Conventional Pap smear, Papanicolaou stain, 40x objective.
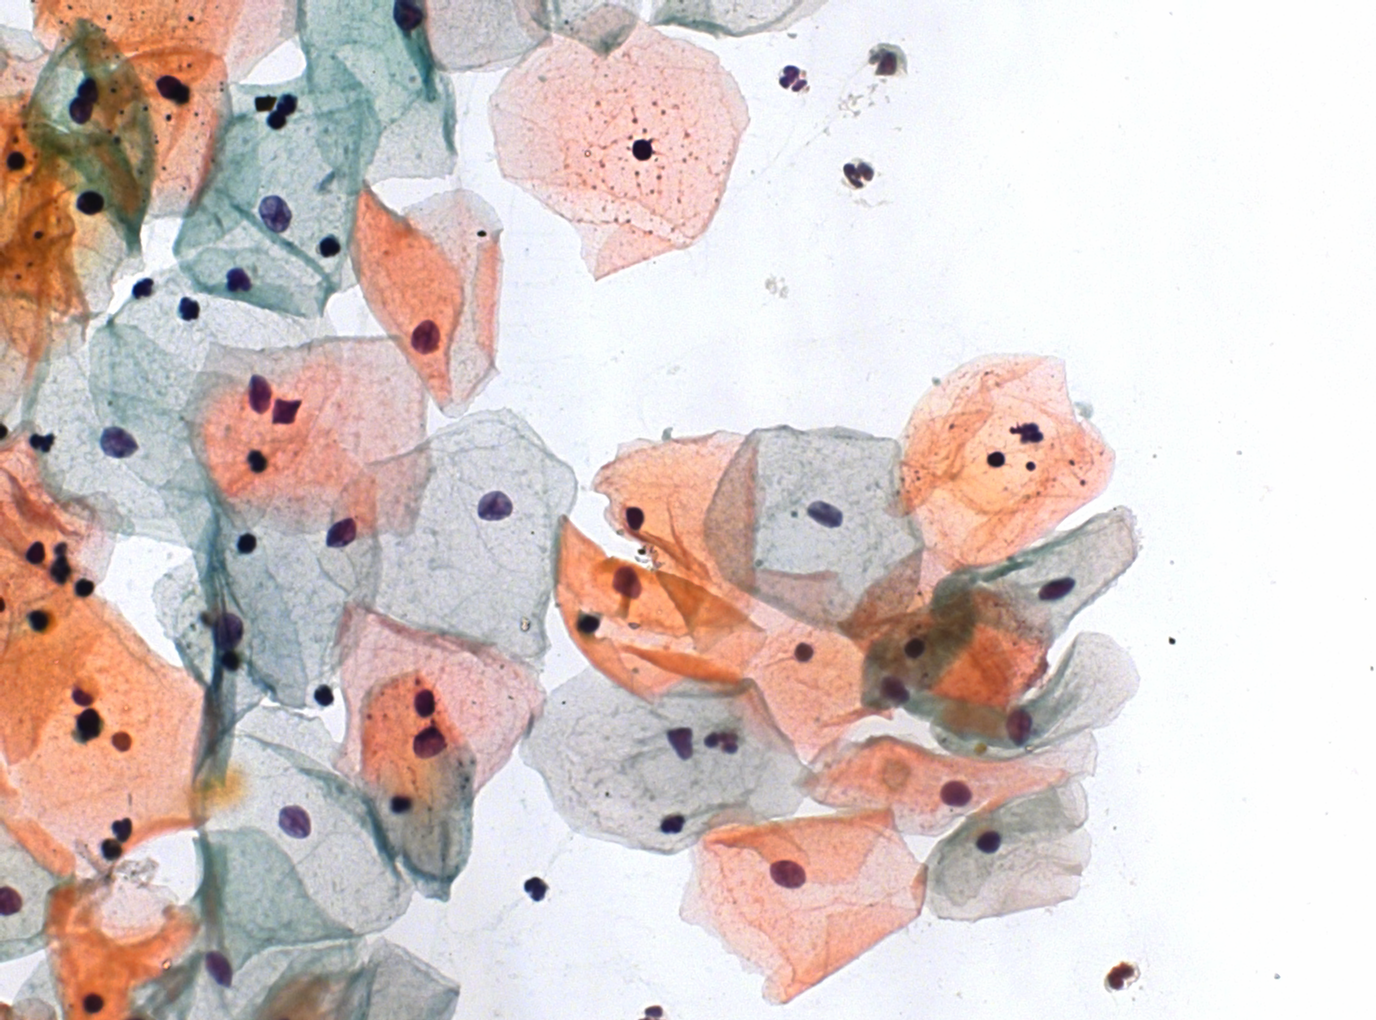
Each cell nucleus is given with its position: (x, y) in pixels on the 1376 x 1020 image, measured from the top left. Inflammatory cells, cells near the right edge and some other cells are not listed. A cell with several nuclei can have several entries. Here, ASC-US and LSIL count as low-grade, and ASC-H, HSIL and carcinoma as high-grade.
- (408, 13): NILM
- (168, 86): NILM
- (80, 109): NILM
- (279, 121): NILM
- (643, 151): NILM
- (16, 158): NILM
- (93, 201): NILM
- (279, 215): NILM
- (428, 339): NILM
- (261, 391): NILM
- (287, 411): NILM
- (121, 436): NILM
- (995, 458): NILM
- (496, 505): NILM
- (830, 508): NILM
- (633, 511): NILM
- (342, 533): NILM
- (249, 541): NILM
- (629, 582): NILM
- (1063, 589): NILM
- (231, 630): NILM
- (913, 649): NILM
- (805, 656): NILM
- (427, 696): NILM
- (1019, 726): NILM
- (684, 740): NILM
- (433, 746): NILM
- (958, 790): NILM
- (300, 823): NILM
- (993, 842): NILM
- (784, 874): NILM
- (8, 902): NILM
- (221, 969): NILM
- (94, 1002): NILM
Most severe finding listed: negative for intraepithelial lesion or malignancy (NILM).